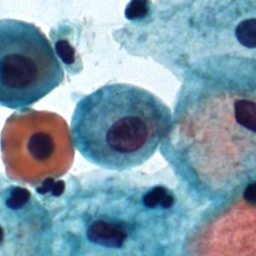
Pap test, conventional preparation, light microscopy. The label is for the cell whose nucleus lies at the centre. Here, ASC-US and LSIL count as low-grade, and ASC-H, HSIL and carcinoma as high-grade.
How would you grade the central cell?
Read as negative (NILM).